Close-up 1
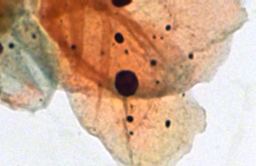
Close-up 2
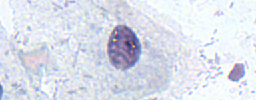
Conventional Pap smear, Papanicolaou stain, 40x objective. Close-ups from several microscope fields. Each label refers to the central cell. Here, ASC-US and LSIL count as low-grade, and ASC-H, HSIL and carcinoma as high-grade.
Close-up 1: negative for intraepithelial lesion or malignancy (NILM)
Close-up 2: negative for intraepithelial lesion or malignancy (NILM)